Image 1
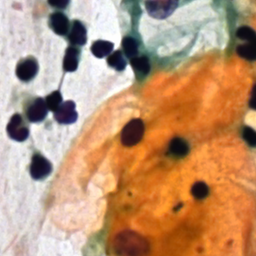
Conventional Pap smear, Papanicolaou stain, 40x objective.
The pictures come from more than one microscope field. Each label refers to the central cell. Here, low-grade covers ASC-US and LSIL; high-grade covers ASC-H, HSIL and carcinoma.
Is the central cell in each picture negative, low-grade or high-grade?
Interpretation: NILM.
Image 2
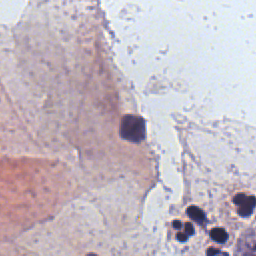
Classified as NILM.
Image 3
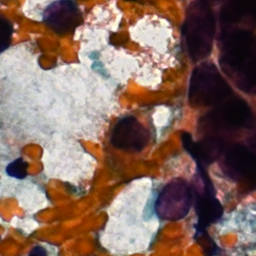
Interpretation: high-grade squamous abnormality (ASC-H, HSIL or carcinoma).
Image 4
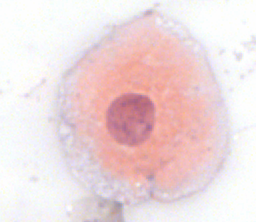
Interpretation: low-grade range, ASC-US to LSIL.
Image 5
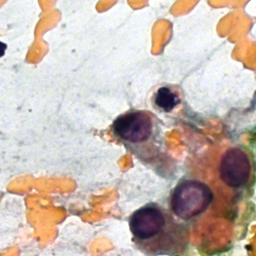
Read as NILM.
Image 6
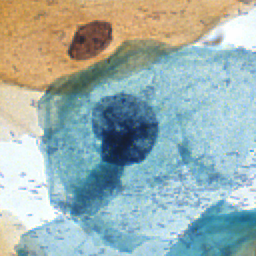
Classified as low-grade range, ASC-US to LSIL.